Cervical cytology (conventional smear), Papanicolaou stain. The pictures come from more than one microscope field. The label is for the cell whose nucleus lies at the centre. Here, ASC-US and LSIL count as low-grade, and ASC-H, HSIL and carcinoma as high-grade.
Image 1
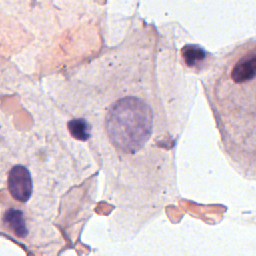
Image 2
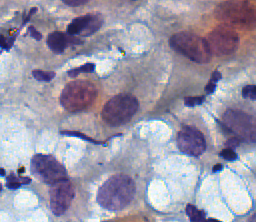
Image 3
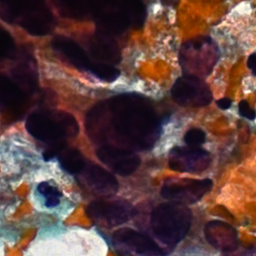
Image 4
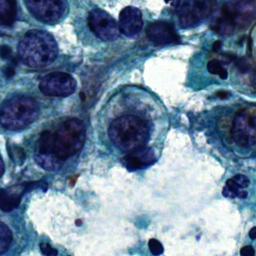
Image 1: low-grade (ASC-US or LSIL)
Image 2: negative (NILM)
Image 3: high-grade (ASC-H or worse)
Image 4: high-grade (ASC-H or worse)